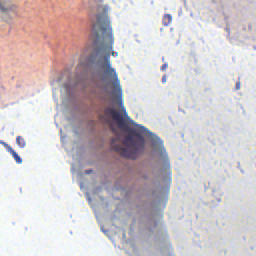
Pap test, conventional preparation, light microscopy.
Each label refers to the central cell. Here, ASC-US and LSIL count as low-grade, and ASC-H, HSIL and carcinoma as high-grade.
{"grade": "NILM"}